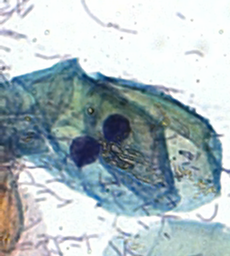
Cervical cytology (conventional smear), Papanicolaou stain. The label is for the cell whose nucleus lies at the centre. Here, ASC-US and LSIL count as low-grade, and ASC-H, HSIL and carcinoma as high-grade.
Read as NILM.